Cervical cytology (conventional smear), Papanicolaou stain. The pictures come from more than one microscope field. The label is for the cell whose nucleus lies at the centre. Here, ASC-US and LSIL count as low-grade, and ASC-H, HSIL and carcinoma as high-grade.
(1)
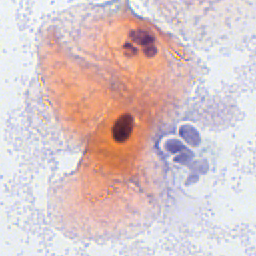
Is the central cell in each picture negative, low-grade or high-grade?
Read as negative (NILM).
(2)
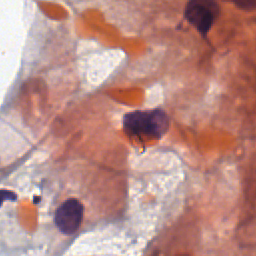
Interpretation: negative (NILM).
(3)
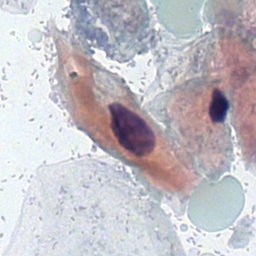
Read as low-grade (ASC-US or LSIL).
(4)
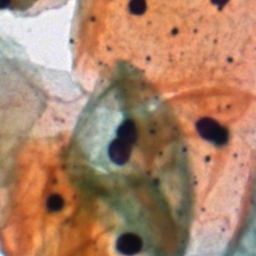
Seen here: negative (NILM).
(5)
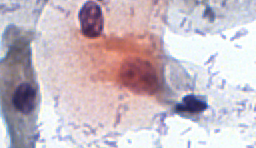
Interpretation: negative (NILM).